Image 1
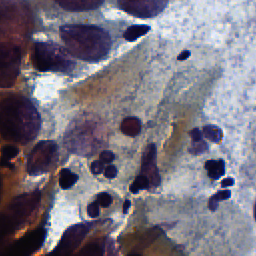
Cervical cytology (conventional smear), Papanicolaou stain.
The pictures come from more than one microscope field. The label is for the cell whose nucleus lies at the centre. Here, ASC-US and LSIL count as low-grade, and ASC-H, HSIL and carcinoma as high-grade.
Read as NILM.
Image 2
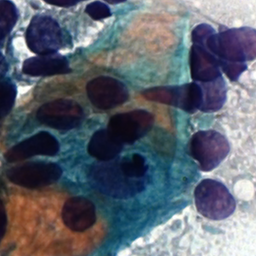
Interpretation: high-grade range, ASC-H to squamous cell carcinoma.
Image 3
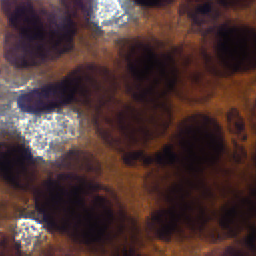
Interpretation: high-grade range, ASC-H to squamous cell carcinoma.
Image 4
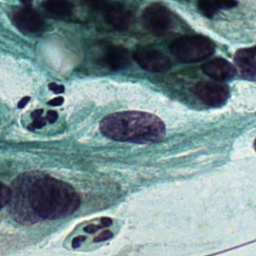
Atypical or low-grade squamous change (ASC-US or LSIL).
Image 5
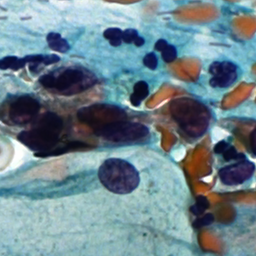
Read as high-grade range, ASC-H to squamous cell carcinoma.
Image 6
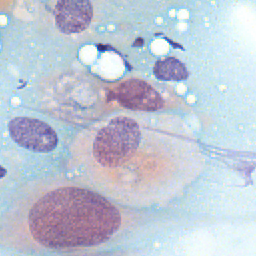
Read as NILM.
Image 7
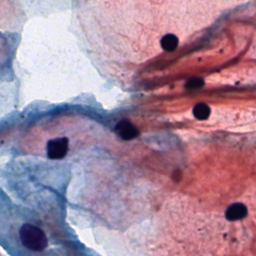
Classified as NILM.
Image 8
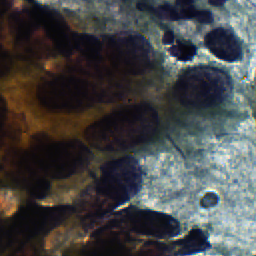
Read as high-grade range, ASC-H to squamous cell carcinoma.